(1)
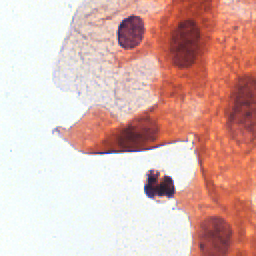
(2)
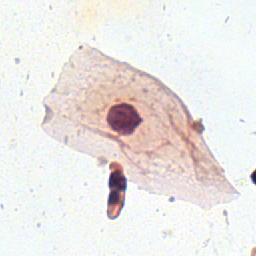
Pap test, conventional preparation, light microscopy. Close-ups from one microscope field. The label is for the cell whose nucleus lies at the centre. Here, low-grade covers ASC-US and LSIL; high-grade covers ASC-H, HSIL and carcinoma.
Image 1: atypical or low-grade squamous change (ASC-US or LSIL)
Image 2: negative (NILM)